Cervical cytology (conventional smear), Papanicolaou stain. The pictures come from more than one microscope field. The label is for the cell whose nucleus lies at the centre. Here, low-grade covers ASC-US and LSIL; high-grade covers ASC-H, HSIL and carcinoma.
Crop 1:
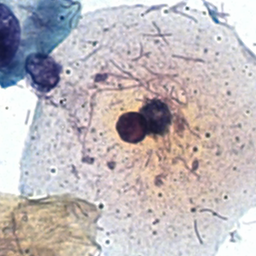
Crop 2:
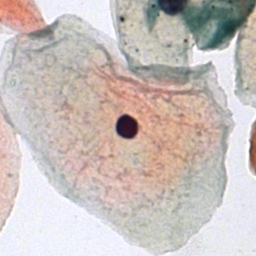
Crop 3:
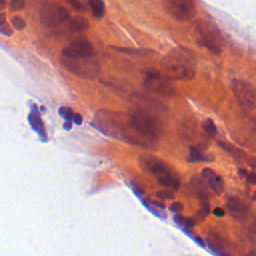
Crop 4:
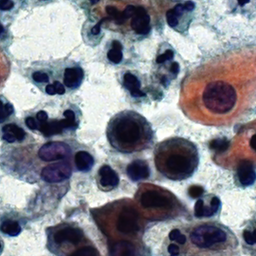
Crop 1: negative (NILM)
Crop 2: negative (NILM)
Crop 3: low-grade
Crop 4: high-grade range, ASC-H to squamous cell carcinoma